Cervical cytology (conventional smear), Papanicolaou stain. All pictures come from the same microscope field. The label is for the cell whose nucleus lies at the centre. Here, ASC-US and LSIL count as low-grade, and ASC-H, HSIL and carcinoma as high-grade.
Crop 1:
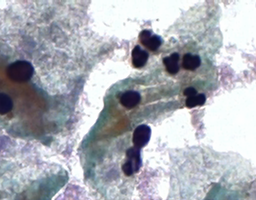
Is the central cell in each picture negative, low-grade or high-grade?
Interpretation: negative (NILM).
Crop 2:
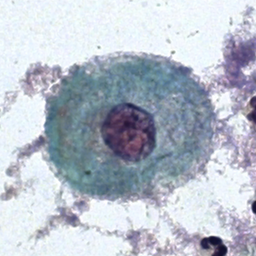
Seen here: low-grade (ASC-US or LSIL).
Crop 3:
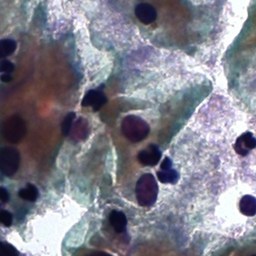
Negative (NILM).
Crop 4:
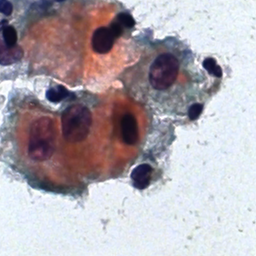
Read as negative (NILM).
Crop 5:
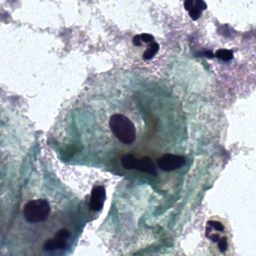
Interpretation: negative (NILM).